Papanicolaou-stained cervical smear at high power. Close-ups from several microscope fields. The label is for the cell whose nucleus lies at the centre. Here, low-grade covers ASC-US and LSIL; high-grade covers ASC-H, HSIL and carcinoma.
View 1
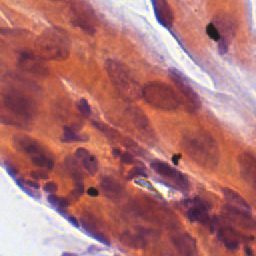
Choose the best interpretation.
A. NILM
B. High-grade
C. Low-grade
C. Low-grade
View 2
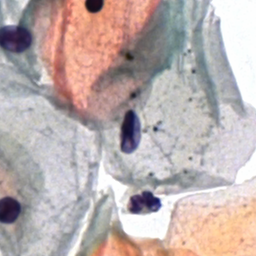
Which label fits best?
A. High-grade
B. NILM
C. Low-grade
B. NILM